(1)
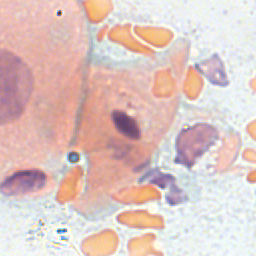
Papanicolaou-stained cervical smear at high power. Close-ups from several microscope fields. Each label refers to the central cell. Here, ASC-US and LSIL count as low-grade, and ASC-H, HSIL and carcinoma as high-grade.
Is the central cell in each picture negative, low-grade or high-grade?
Seen here: NILM.
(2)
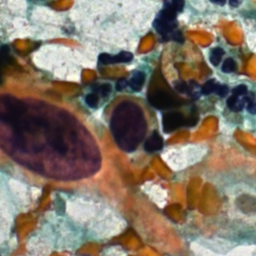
Seen here: high-grade squamous abnormality (ASC-H, HSIL or carcinoma).
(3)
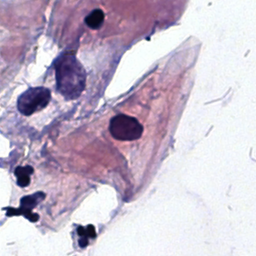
Read as NILM.
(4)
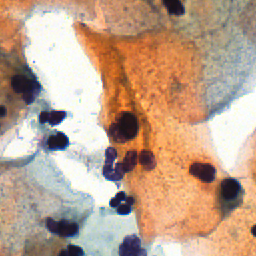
Interpretation: NILM.
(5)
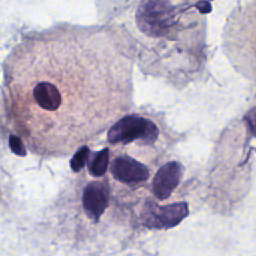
NILM.
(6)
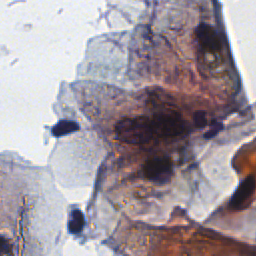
Read as NILM.
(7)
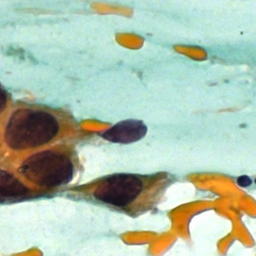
High-grade squamous abnormality (ASC-H, HSIL or carcinoma).
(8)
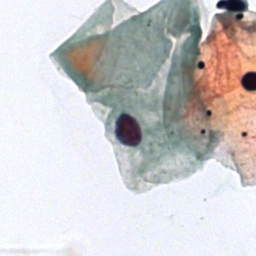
Read as NILM.